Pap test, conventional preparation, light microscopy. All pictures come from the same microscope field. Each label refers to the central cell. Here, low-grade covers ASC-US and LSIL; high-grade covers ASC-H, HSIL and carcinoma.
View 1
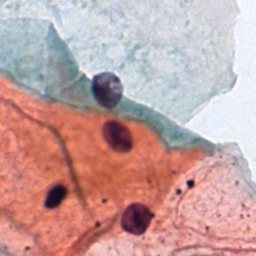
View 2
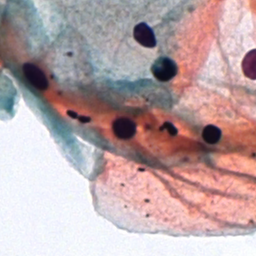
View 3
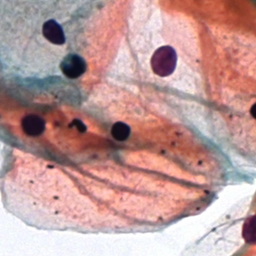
View 1: NILM
View 2: NILM
View 3: NILM